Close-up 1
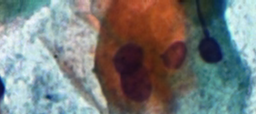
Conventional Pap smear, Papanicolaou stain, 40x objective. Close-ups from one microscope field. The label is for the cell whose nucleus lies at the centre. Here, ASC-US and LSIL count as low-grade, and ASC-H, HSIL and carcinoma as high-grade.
Grade: NILM
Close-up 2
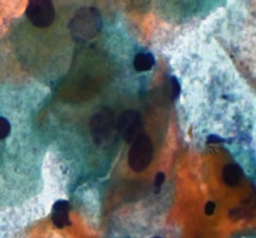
Grade: NILM
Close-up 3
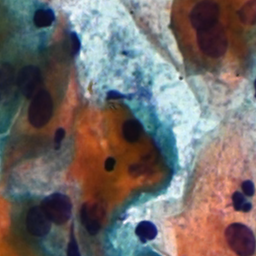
Grade: NILM
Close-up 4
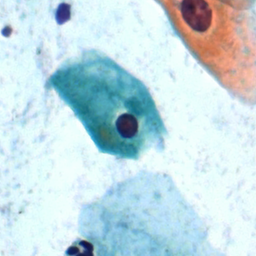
Grade: NILM
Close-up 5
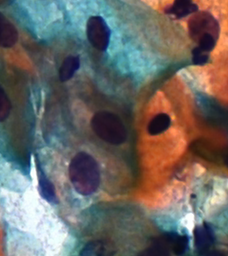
Grade: NILM
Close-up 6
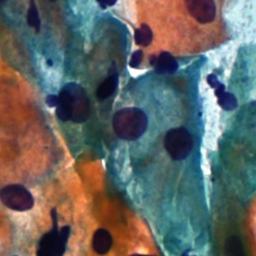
Grade: NILM
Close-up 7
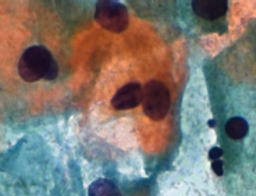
Grade: NILM
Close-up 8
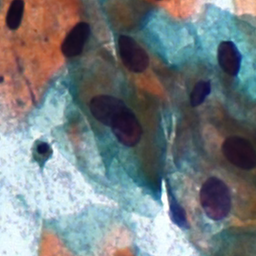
Grade: NILM